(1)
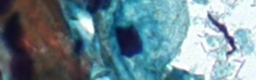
Papanicolaou-stained cervical smear at high power.
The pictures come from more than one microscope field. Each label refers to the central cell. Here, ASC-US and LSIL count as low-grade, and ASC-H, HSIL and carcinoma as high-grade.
Negative (NILM).
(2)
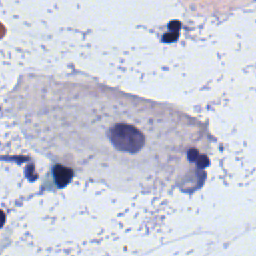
Interpretation: negative (NILM).
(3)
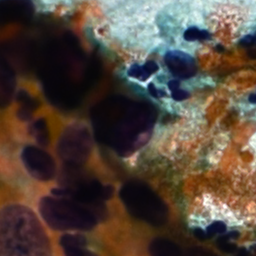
Classified as high-grade range, ASC-H to squamous cell carcinoma.
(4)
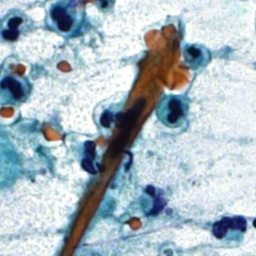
Interpretation: high-grade range, ASC-H to squamous cell carcinoma.
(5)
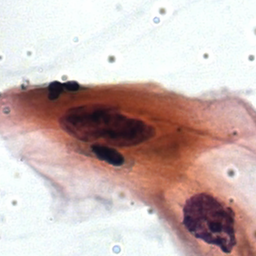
Read as low-grade.